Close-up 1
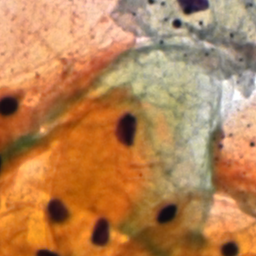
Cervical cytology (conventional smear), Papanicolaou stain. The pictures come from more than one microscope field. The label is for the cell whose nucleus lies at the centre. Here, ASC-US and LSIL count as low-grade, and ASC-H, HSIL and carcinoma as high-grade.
Interpretation: NILM.
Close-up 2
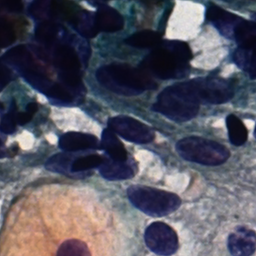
Classified as high-grade.
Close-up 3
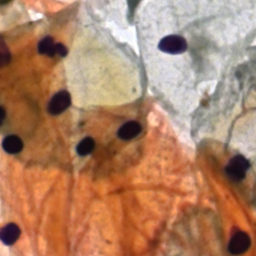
NILM.
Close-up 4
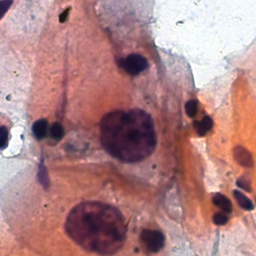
Classified as atypical or low-grade squamous change (ASC-US or LSIL).
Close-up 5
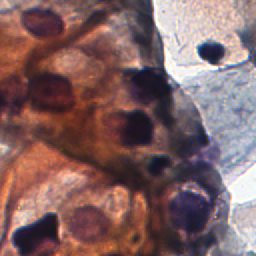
Seen here: atypical or low-grade squamous change (ASC-US or LSIL).